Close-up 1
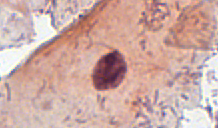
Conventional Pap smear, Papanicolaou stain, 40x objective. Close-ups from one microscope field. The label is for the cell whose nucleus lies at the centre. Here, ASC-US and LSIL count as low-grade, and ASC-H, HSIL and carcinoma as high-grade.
Grade: negative (NILM)
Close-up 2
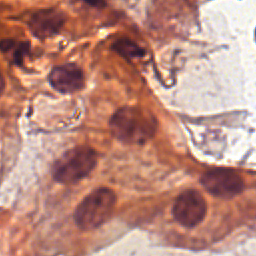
Grade: negative (NILM)